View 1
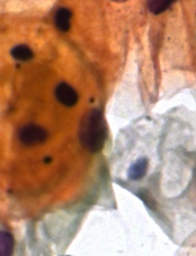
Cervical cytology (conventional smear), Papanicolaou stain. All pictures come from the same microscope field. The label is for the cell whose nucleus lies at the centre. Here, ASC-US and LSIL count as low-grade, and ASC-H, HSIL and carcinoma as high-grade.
Grade: negative for intraepithelial lesion or malignancy (NILM)
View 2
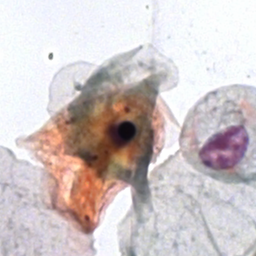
Grade: negative for intraepithelial lesion or malignancy (NILM)
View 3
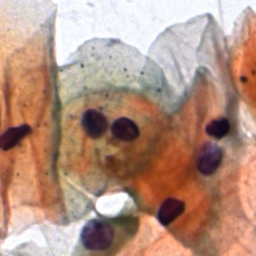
Grade: negative for intraepithelial lesion or malignancy (NILM)
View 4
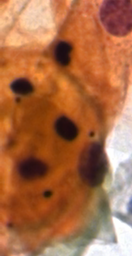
Grade: negative for intraepithelial lesion or malignancy (NILM)
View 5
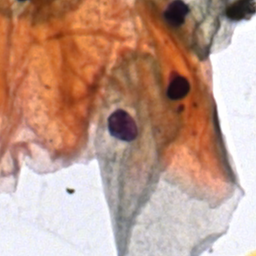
Grade: negative for intraepithelial lesion or malignancy (NILM)